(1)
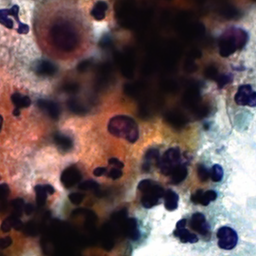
Papanicolaou-stained cervical smear at high power.
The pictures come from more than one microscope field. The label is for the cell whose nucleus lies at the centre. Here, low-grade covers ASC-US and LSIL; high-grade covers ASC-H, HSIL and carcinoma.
Grade: low-grade
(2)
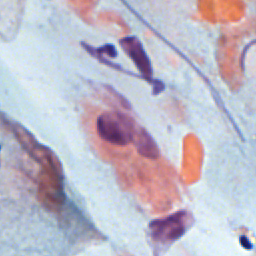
Grade: negative (NILM)